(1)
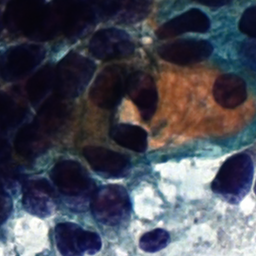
Cervical cytology (conventional smear), Papanicolaou stain.
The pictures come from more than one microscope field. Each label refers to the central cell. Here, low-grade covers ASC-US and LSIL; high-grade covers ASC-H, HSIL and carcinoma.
Read as high-grade squamous abnormality (ASC-H, HSIL or carcinoma).
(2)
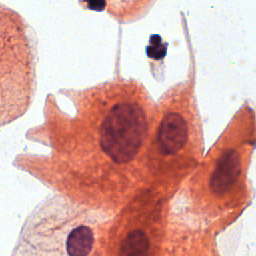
Interpretation: low-grade (ASC-US or LSIL).